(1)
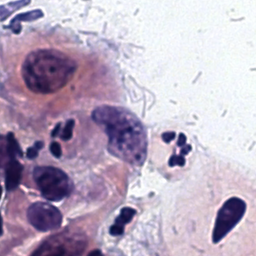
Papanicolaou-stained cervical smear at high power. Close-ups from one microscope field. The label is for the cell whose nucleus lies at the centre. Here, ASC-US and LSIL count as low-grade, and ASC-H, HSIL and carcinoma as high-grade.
Atypical or low-grade squamous change (ASC-US or LSIL).
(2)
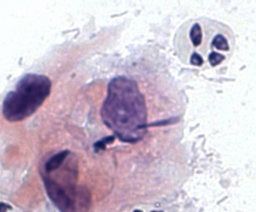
Read as atypical or low-grade squamous change (ASC-US or LSIL).
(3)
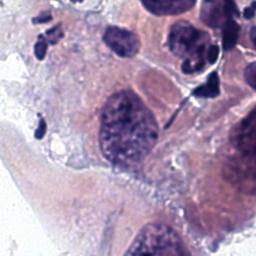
Read as atypical or low-grade squamous change (ASC-US or LSIL).
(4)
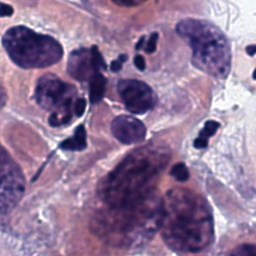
Interpretation: atypical or low-grade squamous change (ASC-US or LSIL).
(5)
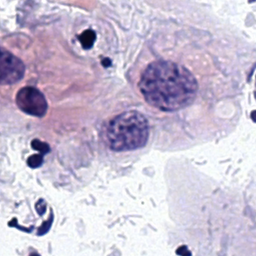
Read as atypical or low-grade squamous change (ASC-US or LSIL).
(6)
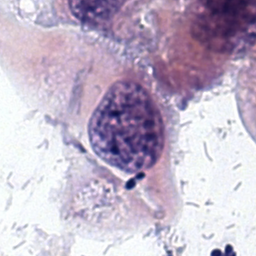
Atypical or low-grade squamous change (ASC-US or LSIL).
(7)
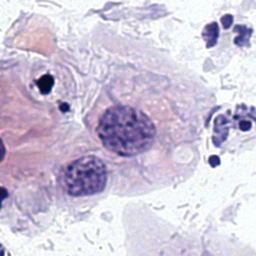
Classified as atypical or low-grade squamous change (ASC-US or LSIL).
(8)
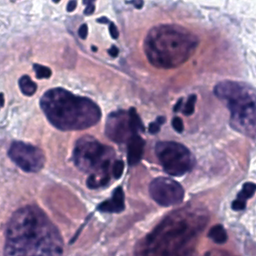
Seen here: atypical or low-grade squamous change (ASC-US or LSIL).